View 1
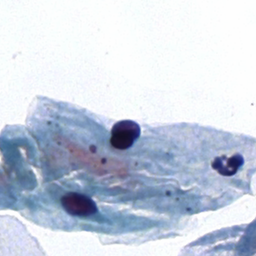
Papanicolaou-stained cervical smear at high power.
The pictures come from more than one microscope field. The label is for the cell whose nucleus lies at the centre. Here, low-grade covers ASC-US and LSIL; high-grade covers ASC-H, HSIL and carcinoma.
Grade: negative (NILM)
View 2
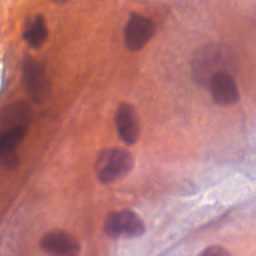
Grade: negative (NILM)
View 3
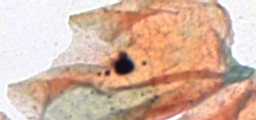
Grade: negative (NILM)
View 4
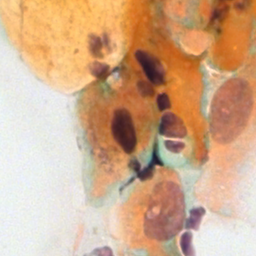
Grade: low-grade range, ASC-US to LSIL
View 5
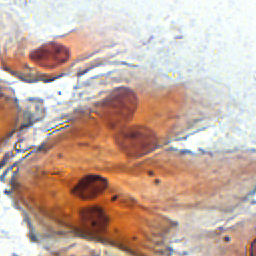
Grade: negative (NILM)